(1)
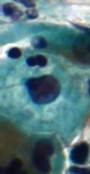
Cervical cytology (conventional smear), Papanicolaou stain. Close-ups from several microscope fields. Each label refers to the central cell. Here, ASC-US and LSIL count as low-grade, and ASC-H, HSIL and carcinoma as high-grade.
Interpretation: NILM.
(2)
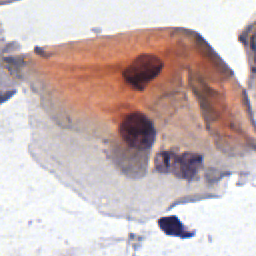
NILM.
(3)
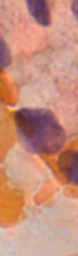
Read as NILM.
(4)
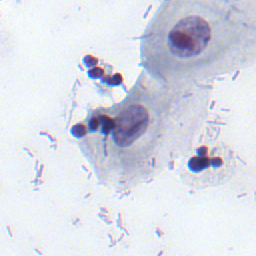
Read as NILM.
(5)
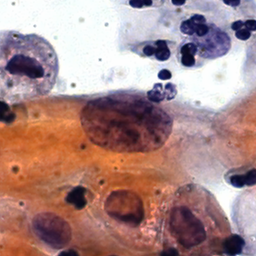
Classified as low-grade range, ASC-US to LSIL.